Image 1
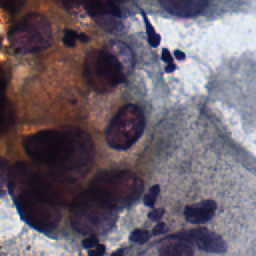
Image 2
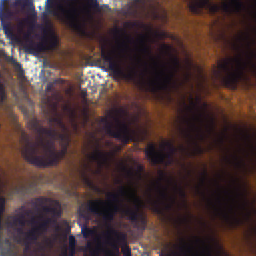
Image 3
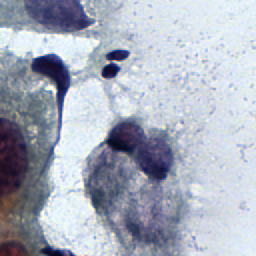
Cervical cytology (conventional smear), Papanicolaou stain.
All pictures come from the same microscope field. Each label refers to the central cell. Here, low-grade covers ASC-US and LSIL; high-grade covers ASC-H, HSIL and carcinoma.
Image 1: high-grade squamous abnormality (ASC-H, HSIL or carcinoma)
Image 2: high-grade squamous abnormality (ASC-H, HSIL or carcinoma)
Image 3: negative (NILM)